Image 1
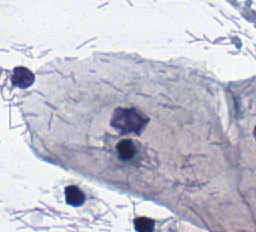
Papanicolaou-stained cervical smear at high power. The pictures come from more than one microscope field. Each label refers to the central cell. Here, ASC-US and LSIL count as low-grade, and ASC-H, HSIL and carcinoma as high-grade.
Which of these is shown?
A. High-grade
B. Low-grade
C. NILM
C. NILM
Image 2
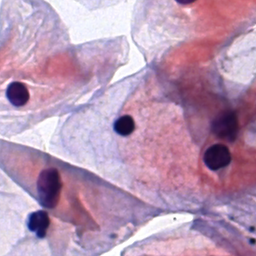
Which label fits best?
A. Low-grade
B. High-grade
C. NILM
C. NILM